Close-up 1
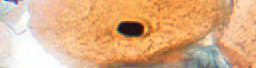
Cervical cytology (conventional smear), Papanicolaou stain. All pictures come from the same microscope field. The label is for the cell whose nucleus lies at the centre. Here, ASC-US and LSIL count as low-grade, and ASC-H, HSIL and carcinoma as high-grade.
Grade: negative for intraepithelial lesion or malignancy (NILM)
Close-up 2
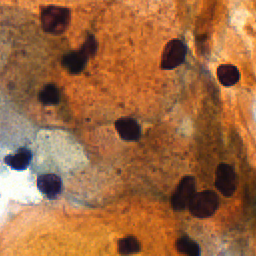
Grade: negative for intraepithelial lesion or malignancy (NILM)
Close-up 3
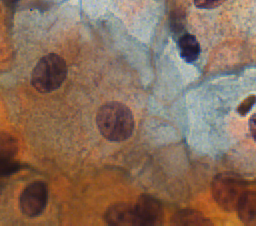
Grade: negative for intraepithelial lesion or malignancy (NILM)
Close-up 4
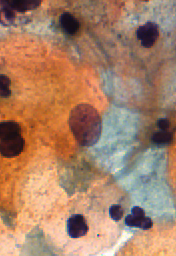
Grade: negative for intraepithelial lesion or malignancy (NILM)
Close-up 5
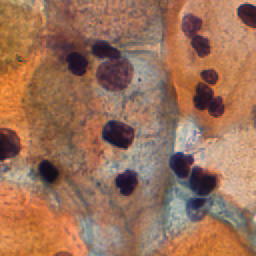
Grade: negative for intraepithelial lesion or malignancy (NILM)